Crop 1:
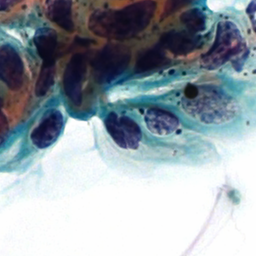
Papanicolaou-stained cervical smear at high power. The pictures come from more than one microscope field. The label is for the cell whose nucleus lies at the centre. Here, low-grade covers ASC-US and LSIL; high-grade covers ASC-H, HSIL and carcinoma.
High-grade squamous abnormality (ASC-H, HSIL or carcinoma).
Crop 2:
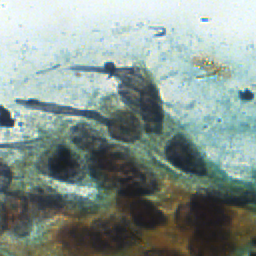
Interpretation: high-grade squamous abnormality (ASC-H, HSIL or carcinoma).